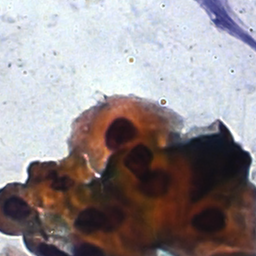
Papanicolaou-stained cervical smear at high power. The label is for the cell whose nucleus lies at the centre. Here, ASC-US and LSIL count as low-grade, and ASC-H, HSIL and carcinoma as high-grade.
Seen here: low-grade.